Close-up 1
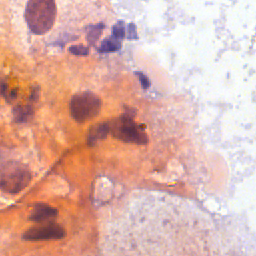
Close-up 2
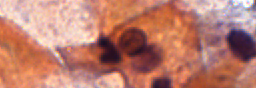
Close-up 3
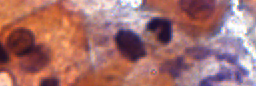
Papanicolaou-stained cervical smear at high power.
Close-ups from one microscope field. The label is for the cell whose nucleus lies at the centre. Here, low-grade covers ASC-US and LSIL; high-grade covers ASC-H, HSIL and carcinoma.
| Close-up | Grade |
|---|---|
| 1 | NILM |
| 2 | NILM |
| 3 | NILM |